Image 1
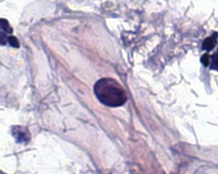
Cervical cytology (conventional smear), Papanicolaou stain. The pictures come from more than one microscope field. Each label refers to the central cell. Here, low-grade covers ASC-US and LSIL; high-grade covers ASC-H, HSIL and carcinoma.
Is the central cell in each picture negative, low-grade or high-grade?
Classified as negative for intraepithelial lesion or malignancy (NILM).
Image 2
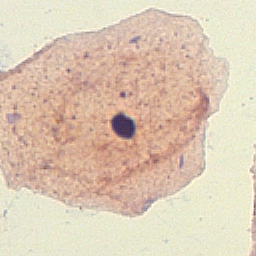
Read as negative for intraepithelial lesion or malignancy (NILM).
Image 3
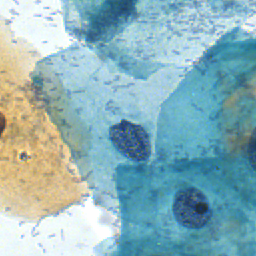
Negative for intraepithelial lesion or malignancy (NILM).
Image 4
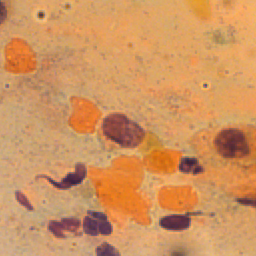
Negative for intraepithelial lesion or malignancy (NILM).